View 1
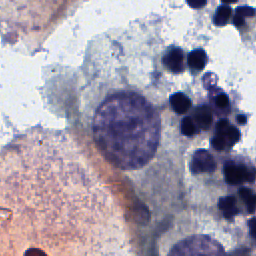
Conventional Pap smear, Papanicolaou stain, 40x objective.
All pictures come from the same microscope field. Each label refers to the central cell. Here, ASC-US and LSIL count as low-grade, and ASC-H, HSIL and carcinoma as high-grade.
Interpretation: low-grade range, ASC-US to LSIL.
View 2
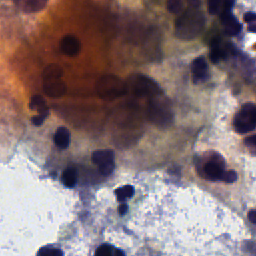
Read as negative (NILM).
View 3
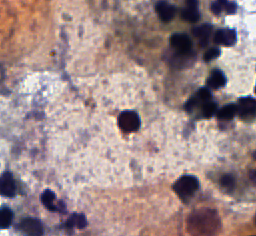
Classified as negative (NILM).